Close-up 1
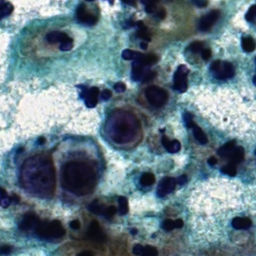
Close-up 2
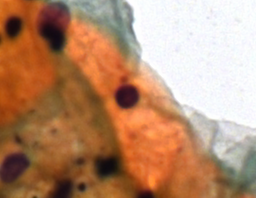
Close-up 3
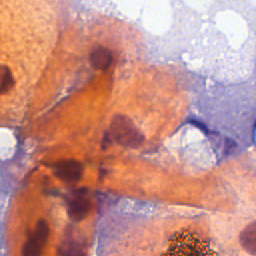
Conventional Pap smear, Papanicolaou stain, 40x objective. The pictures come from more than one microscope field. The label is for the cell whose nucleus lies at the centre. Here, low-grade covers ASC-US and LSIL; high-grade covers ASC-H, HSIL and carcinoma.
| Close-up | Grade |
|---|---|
| 1 | high-grade |
| 2 | negative for intraepithelial lesion or malignancy (NILM) |
| 3 | negative for intraepithelial lesion or malignancy (NILM) |